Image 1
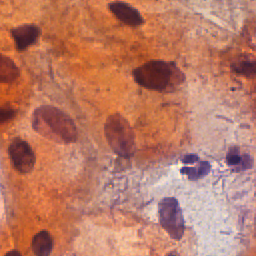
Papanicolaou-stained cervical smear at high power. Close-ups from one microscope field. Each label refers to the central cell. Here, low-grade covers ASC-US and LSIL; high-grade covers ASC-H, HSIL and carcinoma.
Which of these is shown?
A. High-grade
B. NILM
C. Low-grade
B. NILM
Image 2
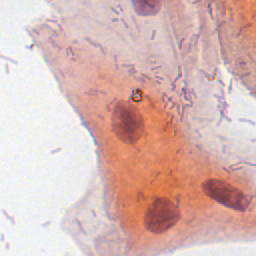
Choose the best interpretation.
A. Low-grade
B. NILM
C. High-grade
B. NILM
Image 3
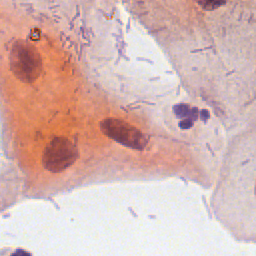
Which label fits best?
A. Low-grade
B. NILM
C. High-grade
B. NILM